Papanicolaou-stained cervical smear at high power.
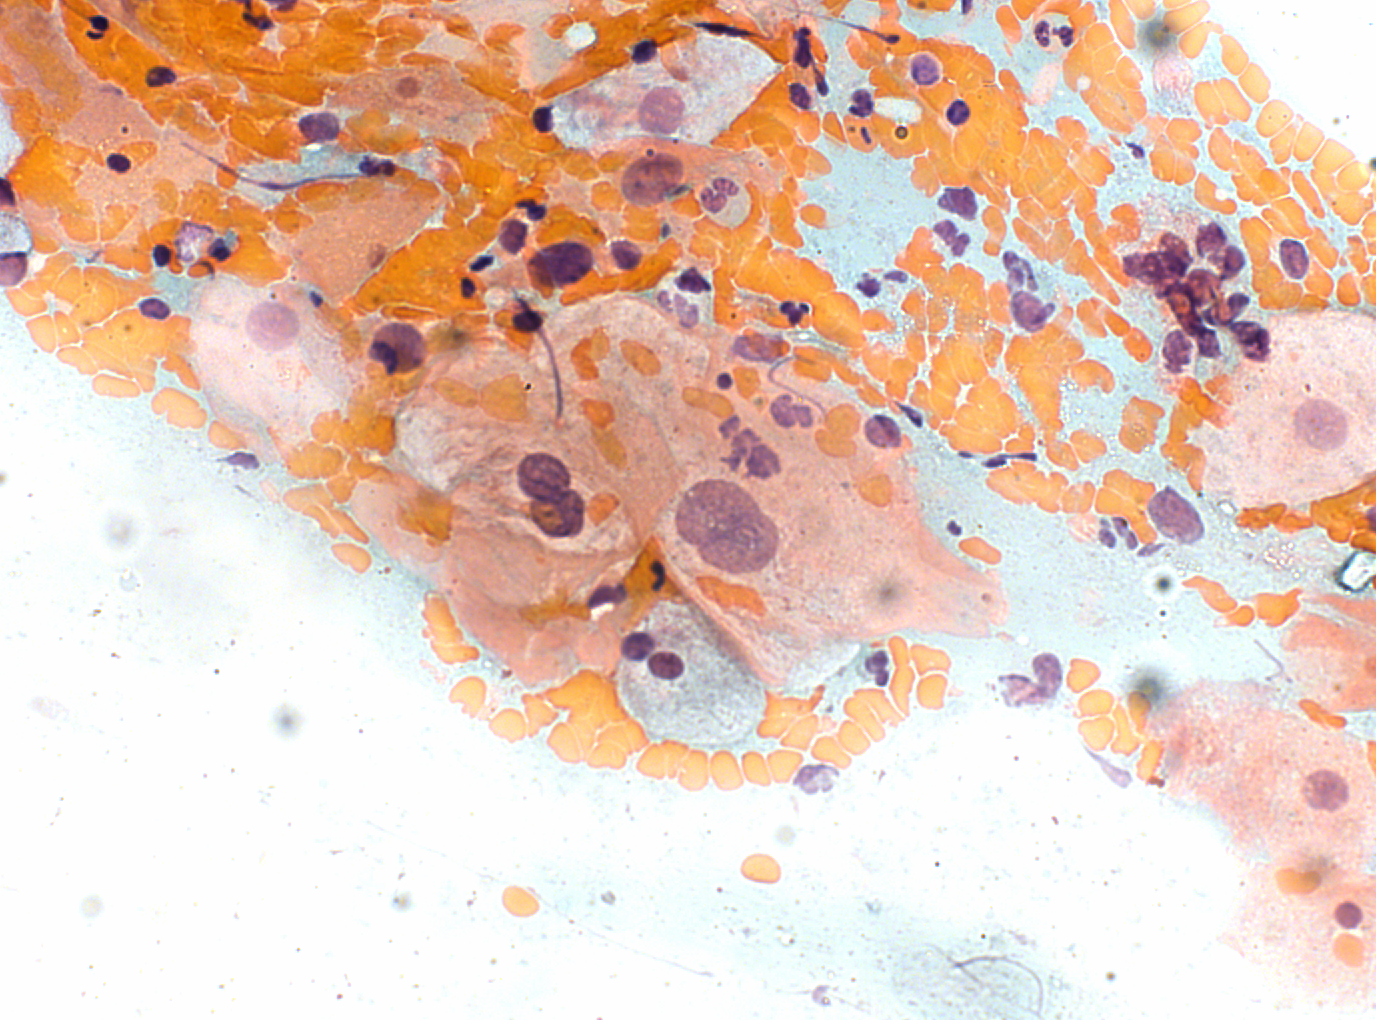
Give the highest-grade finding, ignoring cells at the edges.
Low-grade (ASC-US or LSIL).
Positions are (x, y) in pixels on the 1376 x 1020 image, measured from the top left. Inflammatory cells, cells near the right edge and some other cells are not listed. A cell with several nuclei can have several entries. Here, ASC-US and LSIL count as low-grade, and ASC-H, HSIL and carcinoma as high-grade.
Low-grade (ASC-US or LSIL): (563, 263); (557, 484); (714, 512); (570, 519); (739, 545)
Negative for intraepithelial lesion or malignancy (NILM): (668, 104); (650, 174); (283, 328); (390, 349); (673, 667)
Listed nuclei by grade: 5 NILM and 5 low-grade.